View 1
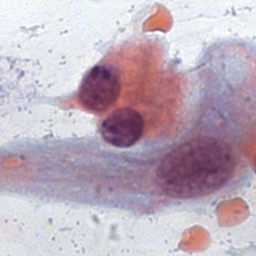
Pap test, conventional preparation, light microscopy.
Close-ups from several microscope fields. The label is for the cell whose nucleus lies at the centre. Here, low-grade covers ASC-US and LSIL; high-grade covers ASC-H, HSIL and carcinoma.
Read as NILM.
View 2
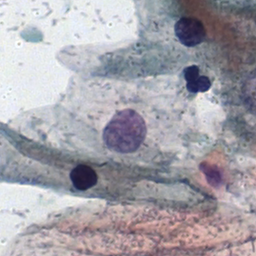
Atypical or low-grade squamous change (ASC-US or LSIL).
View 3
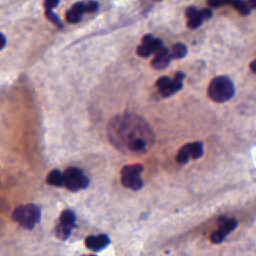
Read as NILM.
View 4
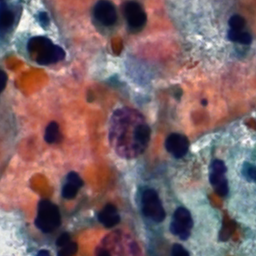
Read as high-grade squamous abnormality (ASC-H, HSIL or carcinoma).
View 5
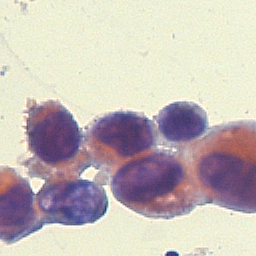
Read as high-grade squamous abnormality (ASC-H, HSIL or carcinoma).